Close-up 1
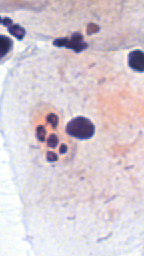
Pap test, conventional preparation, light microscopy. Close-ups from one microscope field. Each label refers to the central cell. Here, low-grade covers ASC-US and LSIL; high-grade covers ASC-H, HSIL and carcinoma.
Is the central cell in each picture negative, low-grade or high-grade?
Read as negative (NILM).
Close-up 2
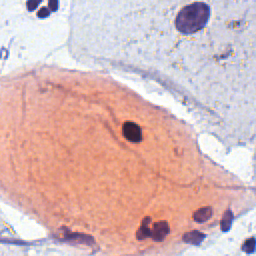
Classified as negative (NILM).
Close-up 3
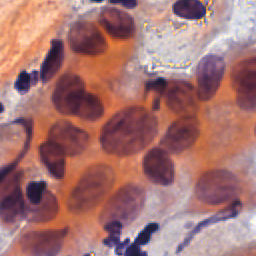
Classified as low-grade.
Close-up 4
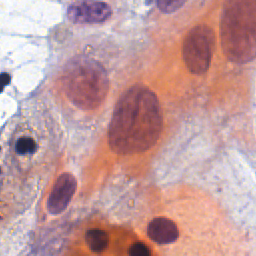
Classified as low-grade.
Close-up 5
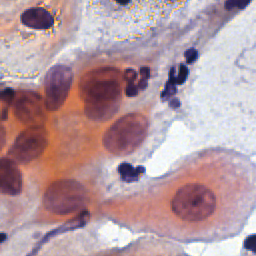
Negative (NILM).